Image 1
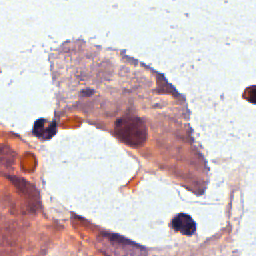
Conventional Pap smear, Papanicolaou stain, 40x objective.
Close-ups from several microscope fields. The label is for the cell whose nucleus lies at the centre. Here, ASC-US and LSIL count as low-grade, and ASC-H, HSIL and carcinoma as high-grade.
Read as NILM.
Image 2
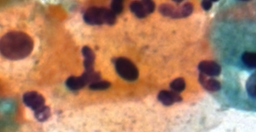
Interpretation: NILM.
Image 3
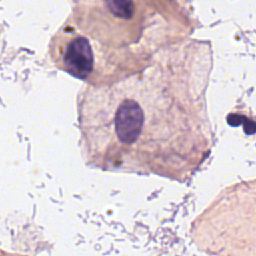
NILM.
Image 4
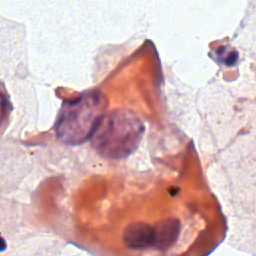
Classified as low-grade range, ASC-US to LSIL.
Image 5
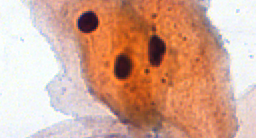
NILM.
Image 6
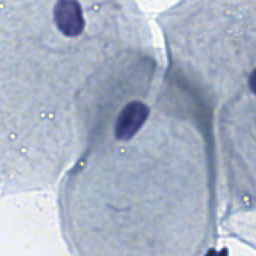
Seen here: NILM.